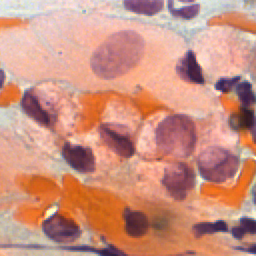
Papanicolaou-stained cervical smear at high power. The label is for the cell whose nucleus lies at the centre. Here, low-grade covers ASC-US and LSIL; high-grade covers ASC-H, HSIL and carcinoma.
Interpretation: negative for intraepithelial lesion or malignancy (NILM).